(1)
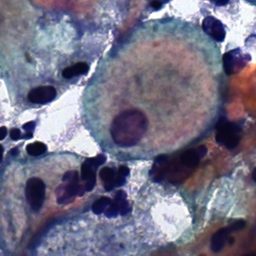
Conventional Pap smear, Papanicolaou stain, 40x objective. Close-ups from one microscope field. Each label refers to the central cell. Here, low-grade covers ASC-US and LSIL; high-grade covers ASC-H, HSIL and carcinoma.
Classified as negative for intraepithelial lesion or malignancy (NILM).
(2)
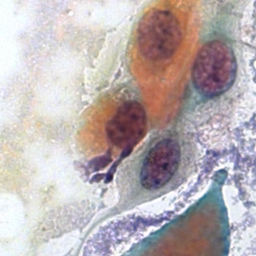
Seen here: negative for intraepithelial lesion or malignancy (NILM).
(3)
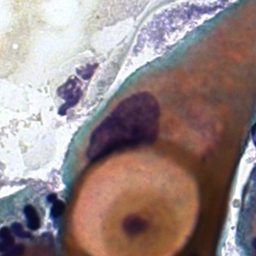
Atypical or low-grade squamous change (ASC-US or LSIL).
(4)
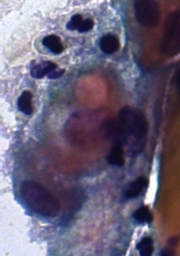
Interpretation: negative for intraepithelial lesion or malignancy (NILM).
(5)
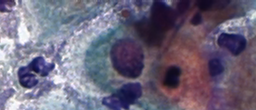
Read as negative for intraepithelial lesion or malignancy (NILM).
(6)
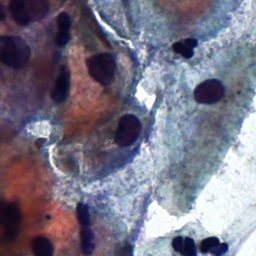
Negative for intraepithelial lesion or malignancy (NILM).